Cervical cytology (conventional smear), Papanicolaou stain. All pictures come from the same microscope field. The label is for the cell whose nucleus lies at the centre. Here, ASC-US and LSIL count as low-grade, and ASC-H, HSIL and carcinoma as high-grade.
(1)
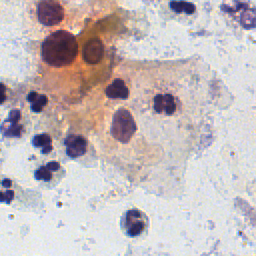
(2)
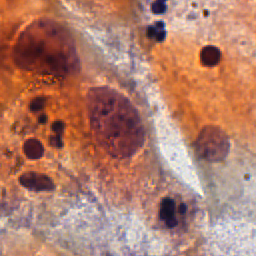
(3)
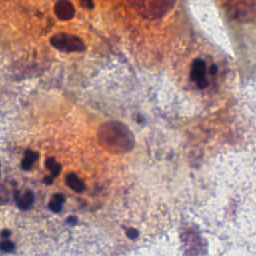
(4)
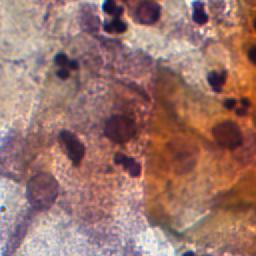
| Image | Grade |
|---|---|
| 1 | NILM |
| 2 | low-grade range, ASC-US to LSIL |
| 3 | NILM |
| 4 | NILM |